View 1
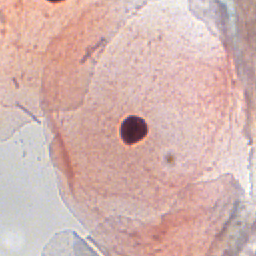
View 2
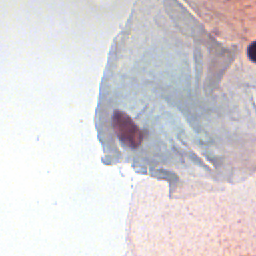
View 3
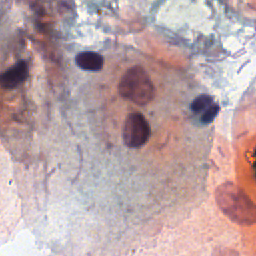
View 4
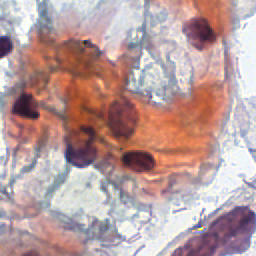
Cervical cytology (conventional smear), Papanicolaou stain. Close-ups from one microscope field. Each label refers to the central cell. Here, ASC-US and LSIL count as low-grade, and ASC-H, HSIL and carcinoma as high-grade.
View 1: negative (NILM)
View 2: negative (NILM)
View 3: negative (NILM)
View 4: negative (NILM)